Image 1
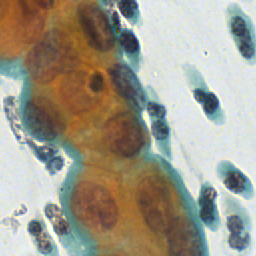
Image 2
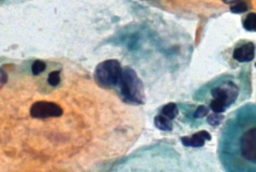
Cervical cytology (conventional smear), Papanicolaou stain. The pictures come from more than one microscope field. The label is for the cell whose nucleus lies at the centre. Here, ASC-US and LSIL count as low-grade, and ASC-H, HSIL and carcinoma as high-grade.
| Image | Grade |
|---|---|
| 1 | negative for intraepithelial lesion or malignancy (NILM) |
| 2 | negative for intraepithelial lesion or malignancy (NILM) |